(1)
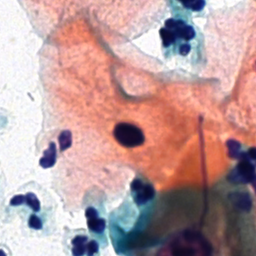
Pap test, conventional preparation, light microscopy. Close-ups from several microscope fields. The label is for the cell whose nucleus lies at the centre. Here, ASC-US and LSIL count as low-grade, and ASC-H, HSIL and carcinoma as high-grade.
Negative (NILM).
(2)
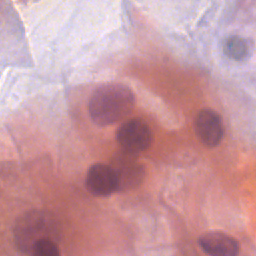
Classified as negative (NILM).
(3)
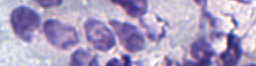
Negative (NILM).
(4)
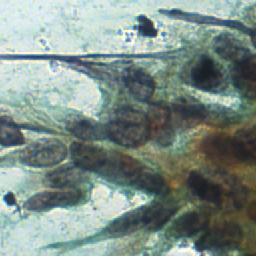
Seen here: high-grade squamous abnormality (ASC-H, HSIL or carcinoma).
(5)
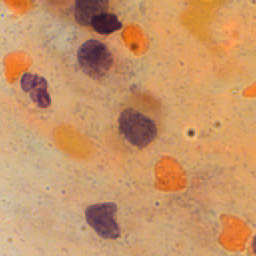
Read as negative (NILM).
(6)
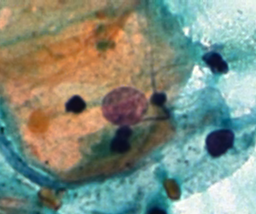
Low-grade (ASC-US or LSIL).
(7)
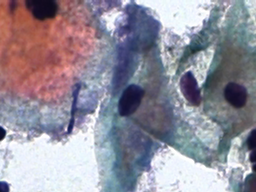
Negative (NILM).
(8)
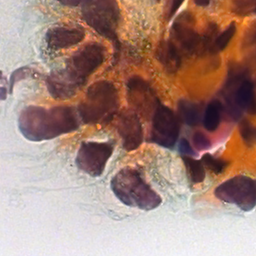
High-grade squamous abnormality (ASC-H, HSIL or carcinoma).